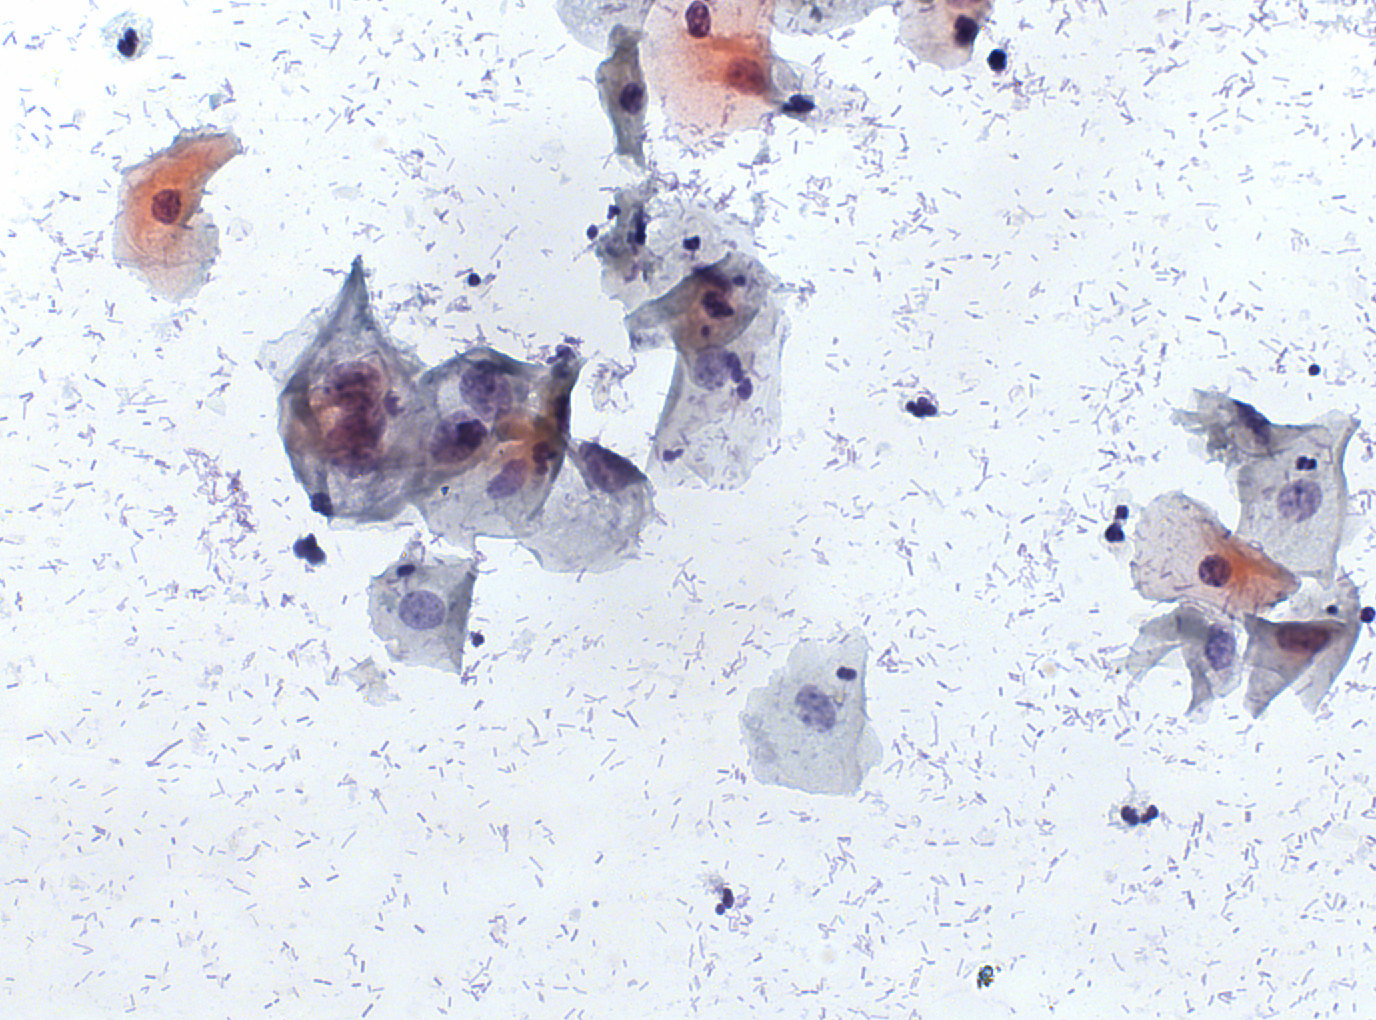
Cervical cytology (conventional smear), Papanicolaou stain.
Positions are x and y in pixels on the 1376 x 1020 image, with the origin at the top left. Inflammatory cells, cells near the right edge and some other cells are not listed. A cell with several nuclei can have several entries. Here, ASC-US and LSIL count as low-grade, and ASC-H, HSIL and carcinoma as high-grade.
1. NILM: x=695, y=15
2. NILM: x=735, y=74
3. NILM: x=630, y=94
4. NILM: x=169, y=203
5. NILM: x=715, y=305
6. NILM: x=713, y=373
7. Low-grade: x=354, y=377
8. Low-grade: x=487, y=385
9. Low-grade: x=367, y=415
10. NILM: x=1255, y=420
11. Low-grade: x=458, y=437
12. Low-grade: x=358, y=442
13. Low-grade: x=608, y=468
14. NILM: x=1214, y=566
15. NILM: x=422, y=605
16. NILM: x=1215, y=650
17. NILM: x=815, y=711
Highest grade among these cells: low-grade (ASC-US or LSIL).